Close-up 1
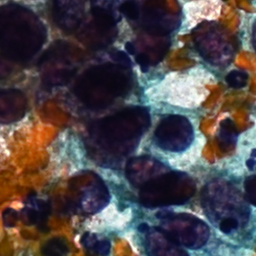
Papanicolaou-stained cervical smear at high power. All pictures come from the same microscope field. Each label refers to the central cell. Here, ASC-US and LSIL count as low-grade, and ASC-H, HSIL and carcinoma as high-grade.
Read as high-grade.
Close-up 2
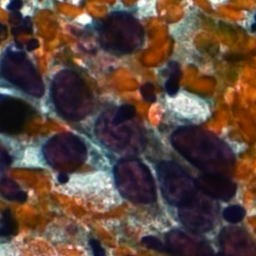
Read as high-grade.
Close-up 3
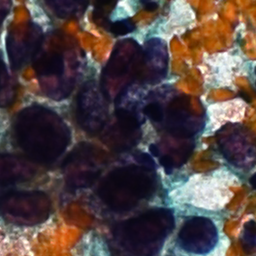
Interpretation: high-grade.
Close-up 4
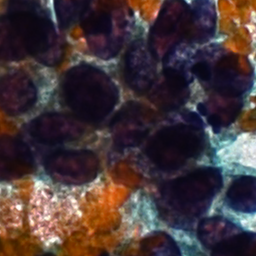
High-grade.
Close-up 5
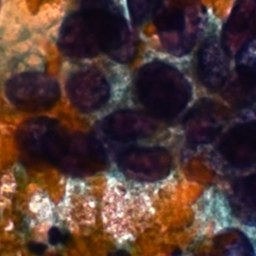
Read as high-grade.